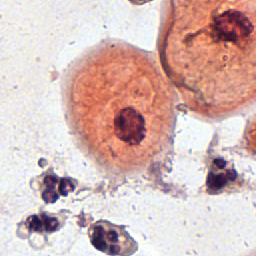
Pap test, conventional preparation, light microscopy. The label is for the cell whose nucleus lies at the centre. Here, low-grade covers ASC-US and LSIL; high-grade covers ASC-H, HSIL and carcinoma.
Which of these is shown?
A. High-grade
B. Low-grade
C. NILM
C. NILM